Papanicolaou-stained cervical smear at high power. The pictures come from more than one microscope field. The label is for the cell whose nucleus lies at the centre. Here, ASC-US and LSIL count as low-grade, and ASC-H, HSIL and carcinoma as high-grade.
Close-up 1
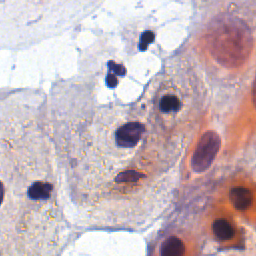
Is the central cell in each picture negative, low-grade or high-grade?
Interpretation: negative (NILM).
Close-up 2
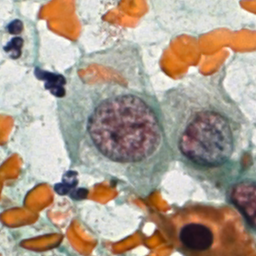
Read as high-grade squamous abnormality (ASC-H, HSIL or carcinoma).
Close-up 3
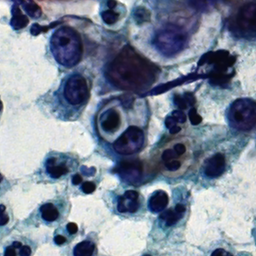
High-grade squamous abnormality (ASC-H, HSIL or carcinoma).
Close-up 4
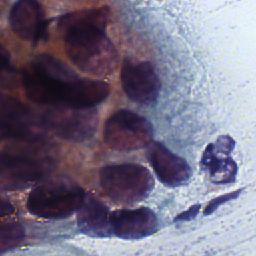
High-grade squamous abnormality (ASC-H, HSIL or carcinoma).
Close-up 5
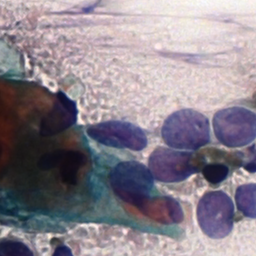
Seen here: high-grade squamous abnormality (ASC-H, HSIL or carcinoma).